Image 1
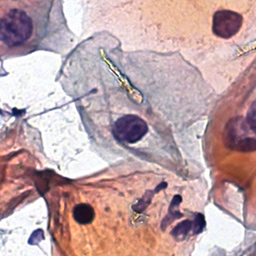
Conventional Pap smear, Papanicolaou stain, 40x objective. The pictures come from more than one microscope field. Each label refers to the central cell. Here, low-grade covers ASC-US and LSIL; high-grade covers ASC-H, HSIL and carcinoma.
{"grade": "NILM"}
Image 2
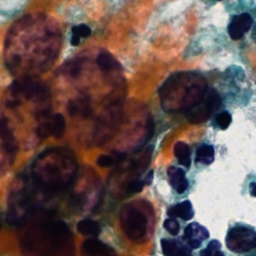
{"grade": "high-grade"}